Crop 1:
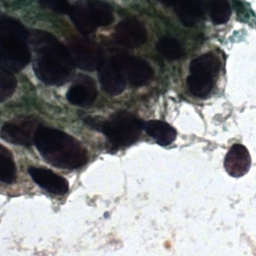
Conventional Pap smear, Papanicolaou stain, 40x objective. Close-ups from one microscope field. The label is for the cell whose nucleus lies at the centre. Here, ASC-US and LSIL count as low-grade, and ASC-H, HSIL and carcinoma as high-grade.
Grade: high-grade range, ASC-H to squamous cell carcinoma
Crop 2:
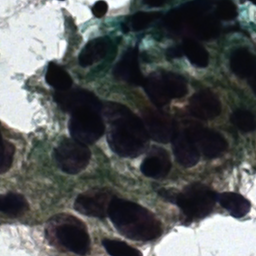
Grade: high-grade range, ASC-H to squamous cell carcinoma
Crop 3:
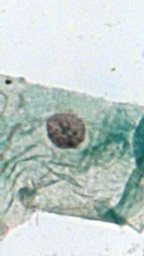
Grade: negative for intraepithelial lesion or malignancy (NILM)
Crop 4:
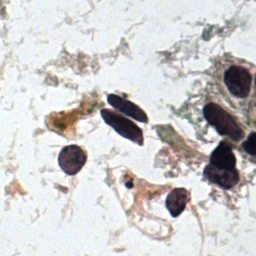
Grade: high-grade range, ASC-H to squamous cell carcinoma